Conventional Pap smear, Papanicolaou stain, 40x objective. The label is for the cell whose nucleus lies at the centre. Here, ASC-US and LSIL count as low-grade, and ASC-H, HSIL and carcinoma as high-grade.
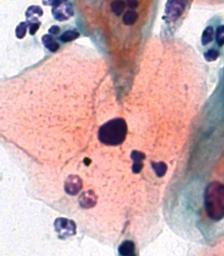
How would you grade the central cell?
Seen here: negative for intraepithelial lesion or malignancy (NILM).